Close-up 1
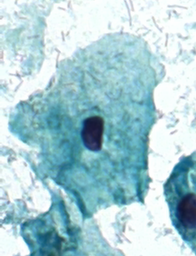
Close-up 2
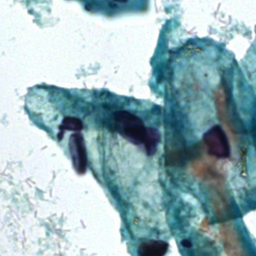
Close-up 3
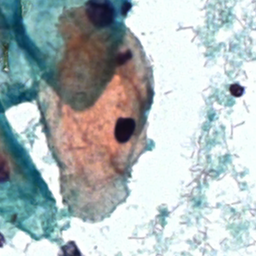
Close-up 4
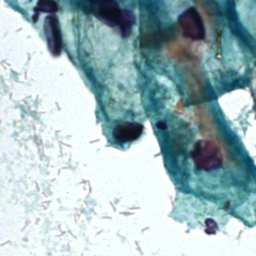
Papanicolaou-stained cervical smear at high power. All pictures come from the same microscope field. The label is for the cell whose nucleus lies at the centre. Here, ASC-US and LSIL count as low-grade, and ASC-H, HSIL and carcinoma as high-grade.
Close-up 1: NILM
Close-up 2: NILM
Close-up 3: NILM
Close-up 4: NILM